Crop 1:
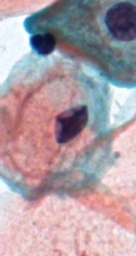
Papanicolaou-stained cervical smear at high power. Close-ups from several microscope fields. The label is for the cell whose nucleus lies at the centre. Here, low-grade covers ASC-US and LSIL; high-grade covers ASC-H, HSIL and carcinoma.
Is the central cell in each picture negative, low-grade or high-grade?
Seen here: NILM.
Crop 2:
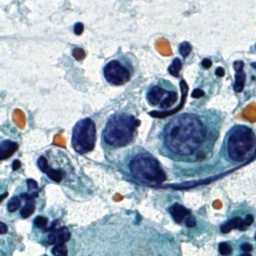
Classified as high-grade squamous abnormality (ASC-H, HSIL or carcinoma).
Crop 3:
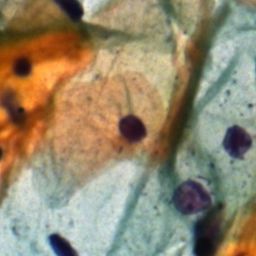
Seen here: NILM.
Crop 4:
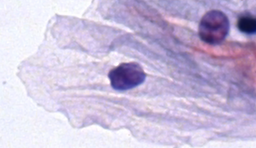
Seen here: NILM.
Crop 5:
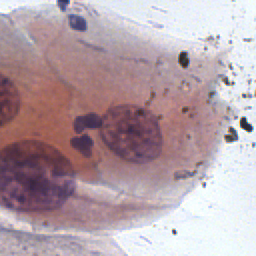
Classified as low-grade range, ASC-US to LSIL.
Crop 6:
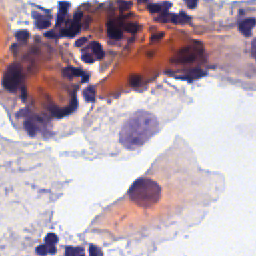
Seen here: NILM.